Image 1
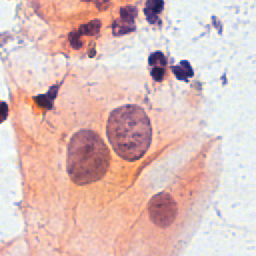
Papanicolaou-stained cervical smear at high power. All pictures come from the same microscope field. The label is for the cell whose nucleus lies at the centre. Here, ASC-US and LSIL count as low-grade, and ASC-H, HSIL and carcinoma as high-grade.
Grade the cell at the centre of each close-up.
Low-grade.
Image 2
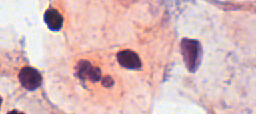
Interpretation: negative for intraepithelial lesion or malignancy (NILM).
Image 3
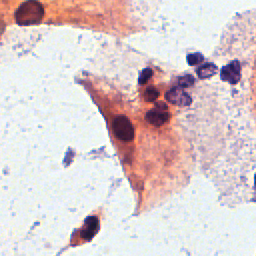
Interpretation: negative for intraepithelial lesion or malignancy (NILM).
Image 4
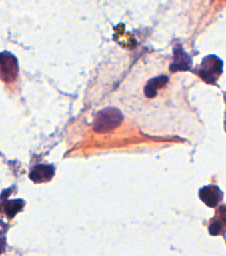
Classified as negative for intraepithelial lesion or malignancy (NILM).